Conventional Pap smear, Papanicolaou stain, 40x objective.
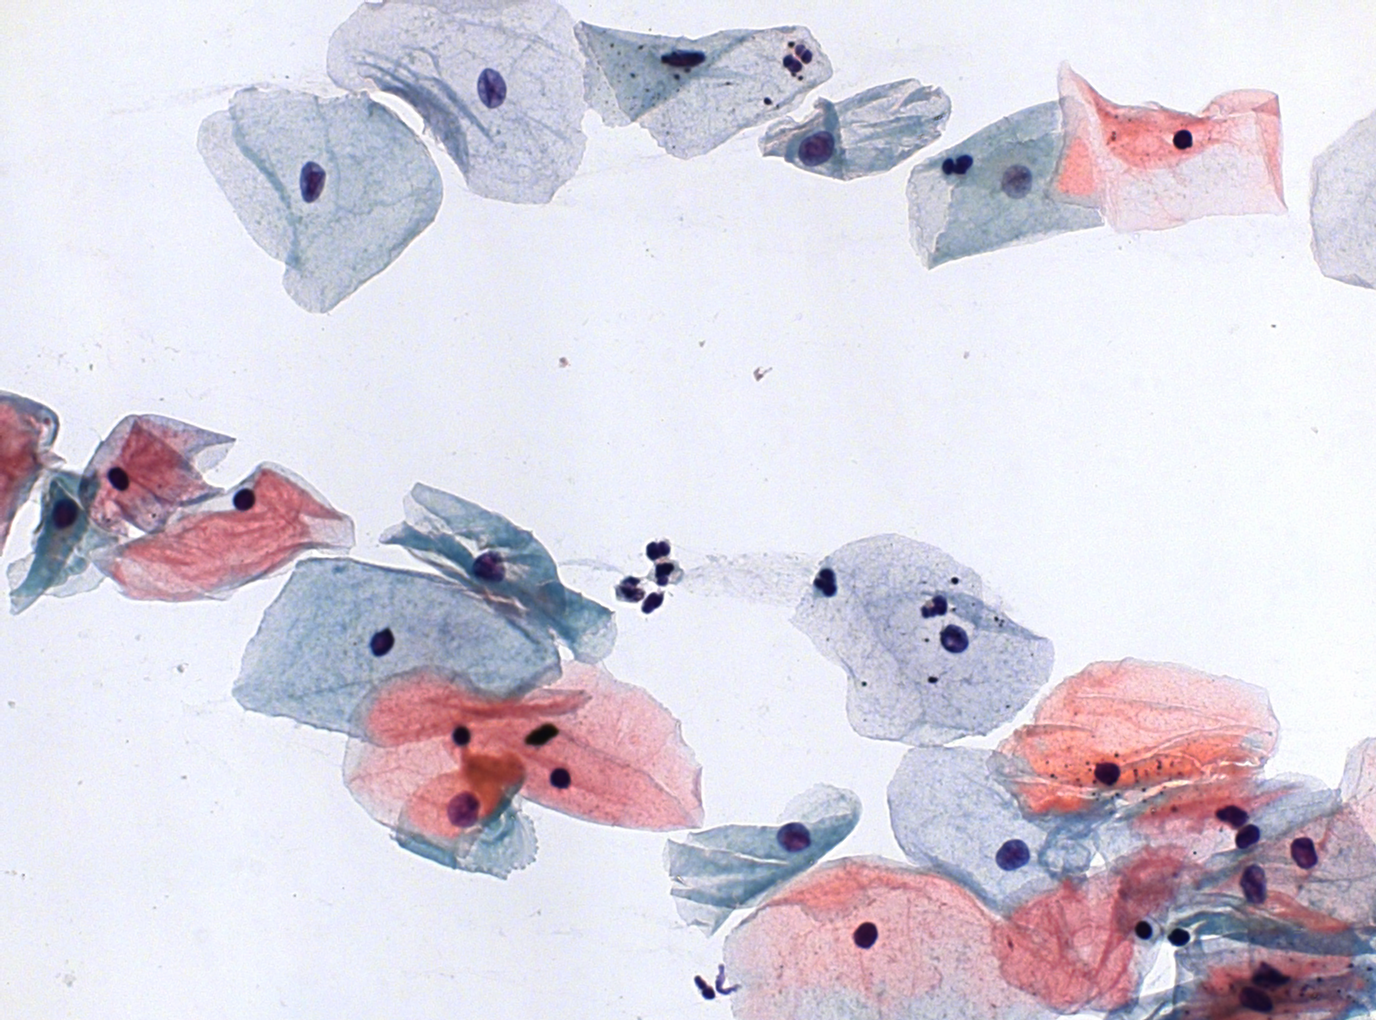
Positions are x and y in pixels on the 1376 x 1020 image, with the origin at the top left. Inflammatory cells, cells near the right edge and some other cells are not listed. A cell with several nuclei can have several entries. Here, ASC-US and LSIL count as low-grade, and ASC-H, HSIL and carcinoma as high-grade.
- x=678, y=55: NILM
- x=494, y=84: NILM
- x=1180, y=139: NILM
- x=822, y=147: NILM
- x=317, y=178: NILM
- x=1019, y=180: NILM
- x=119, y=488: NILM
- x=240, y=490: NILM
- x=489, y=570: NILM
- x=384, y=640: NILM
- x=954, y=640: NILM
- x=465, y=735: NILM
- x=563, y=775: NILM
- x=1103, y=775: NILM
- x=474, y=809: NILM
- x=1234, y=810: NILM
- x=1248, y=833: NILM
- x=799, y=835: NILM
- x=1013, y=848: NILM
- x=1257, y=875: NILM
- x=1145, y=927: NILM
- x=874, y=930: NILM
- x=1189, y=937: NILM
- x=1259, y=1000: NILM
Listed nuclei by grade: 24 NILM.
Highest grade among these cells: negative for intraepithelial lesion or malignancy (NILM).